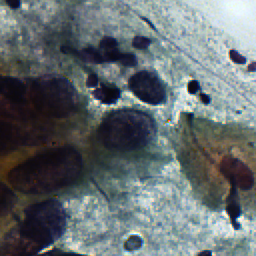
Pap test, conventional preparation, light microscopy.
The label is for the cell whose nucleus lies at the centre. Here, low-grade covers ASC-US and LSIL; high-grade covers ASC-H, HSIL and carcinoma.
Grade: high-grade (ASC-H or worse)